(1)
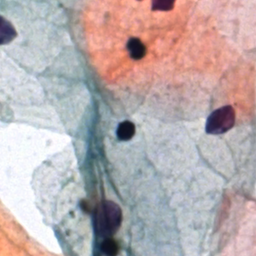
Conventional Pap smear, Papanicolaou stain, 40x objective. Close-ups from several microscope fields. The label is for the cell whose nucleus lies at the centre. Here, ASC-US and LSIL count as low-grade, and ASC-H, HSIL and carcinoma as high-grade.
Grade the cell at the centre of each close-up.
Classified as NILM.
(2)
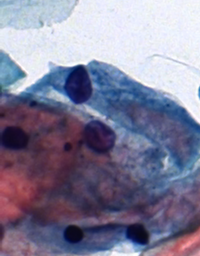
Classified as NILM.
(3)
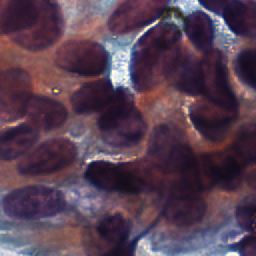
Classified as high-grade (ASC-H or worse).
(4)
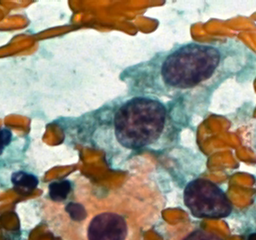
Interpretation: high-grade (ASC-H or worse).